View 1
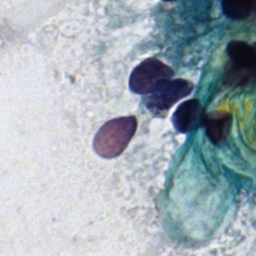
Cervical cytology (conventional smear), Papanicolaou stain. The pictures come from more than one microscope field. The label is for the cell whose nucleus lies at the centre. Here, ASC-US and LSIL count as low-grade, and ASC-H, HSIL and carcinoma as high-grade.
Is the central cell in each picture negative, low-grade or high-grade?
High-grade range, ASC-H to squamous cell carcinoma.
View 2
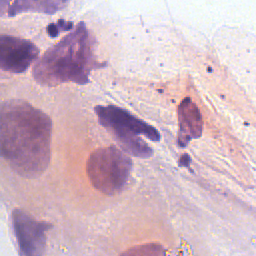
Seen here: low-grade range, ASC-US to LSIL.
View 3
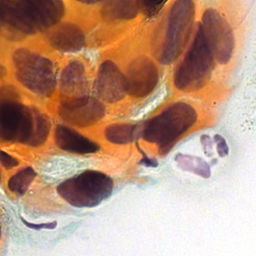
Seen here: high-grade range, ASC-H to squamous cell carcinoma.
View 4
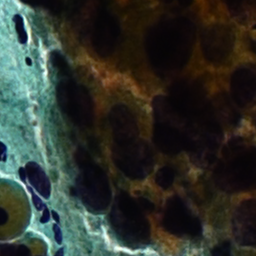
High-grade range, ASC-H to squamous cell carcinoma.
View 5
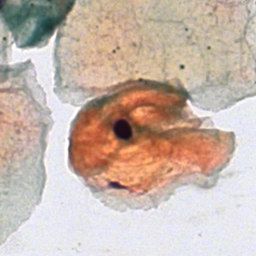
Read as negative (NILM).